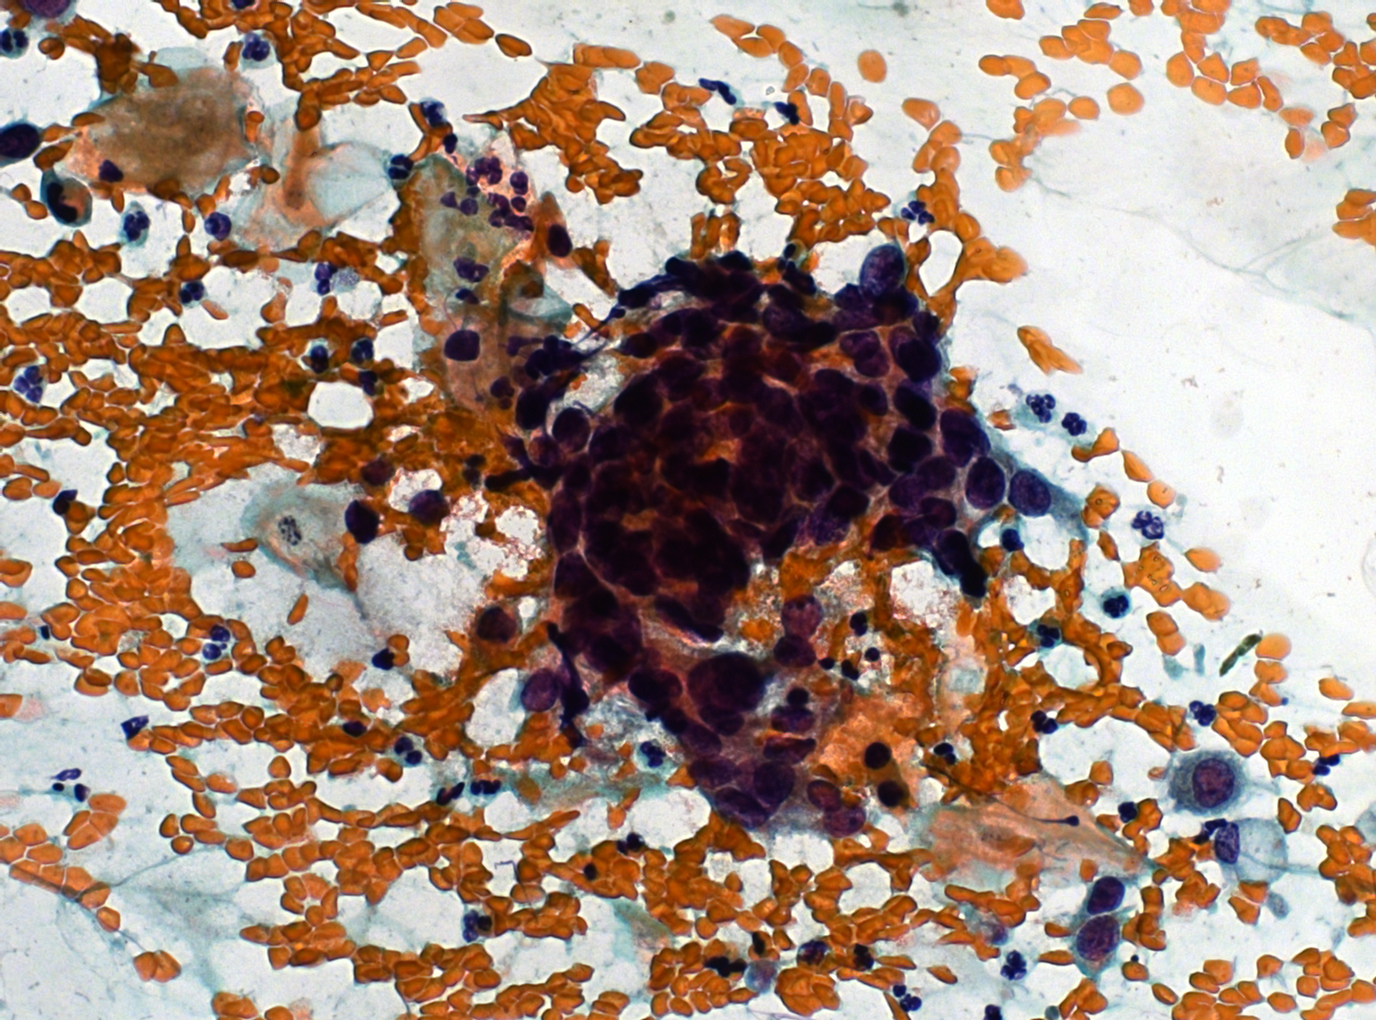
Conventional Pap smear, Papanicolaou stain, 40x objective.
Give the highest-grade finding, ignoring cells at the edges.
High-grade squamous abnormality (ASC-H, HSIL or carcinoma).
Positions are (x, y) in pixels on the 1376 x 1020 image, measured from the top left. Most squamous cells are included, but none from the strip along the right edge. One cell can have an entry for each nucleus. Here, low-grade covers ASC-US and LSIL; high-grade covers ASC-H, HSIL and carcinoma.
High-grade at (22, 138)
High-grade at (888, 268)
High-grade at (692, 283)
High-grade at (798, 283)
High-grade at (780, 295)
High-grade at (896, 299)
High-grade at (669, 334)
Low-grade at (459, 345)
High-grade at (645, 346)
High-grade at (903, 349)
High-grade at (873, 359)
High-grade at (920, 400)
High-grade at (531, 404)
High-grade at (778, 406)
High-grade at (566, 427)
High-grade at (684, 430)
High-grade at (954, 439)
High-grade at (908, 445)
High-grade at (545, 463)
High-grade at (936, 473)
High-grade at (998, 493)
High-grade at (1037, 499)
High-grade at (435, 506)
High-grade at (936, 509)
High-grade at (363, 517)
High-grade at (822, 524)
High-grade at (561, 526)
High-grade at (746, 530)
High-grade at (890, 535)
High-grade at (566, 580)
High-grade at (978, 582)
High-grade at (594, 587)
High-grade at (675, 611)
High-grade at (801, 616)
High-grade at (494, 619)
High-grade at (797, 652)
High-grade at (656, 682)
High-grade at (545, 686)
High-grade at (731, 688)
High-grade at (791, 719)
High-grade at (696, 737)
High-grade at (798, 746)
High-grade at (711, 766)
High-grade at (771, 776)
High-grade at (1212, 781)
High-grade at (822, 794)
High-grade at (747, 805)
High-grade at (845, 815)
High-grade at (1225, 844)
High-grade at (1104, 896)
High-grade at (1098, 941)